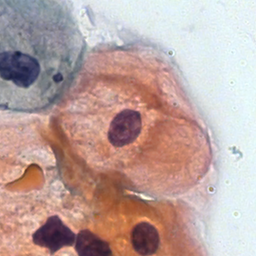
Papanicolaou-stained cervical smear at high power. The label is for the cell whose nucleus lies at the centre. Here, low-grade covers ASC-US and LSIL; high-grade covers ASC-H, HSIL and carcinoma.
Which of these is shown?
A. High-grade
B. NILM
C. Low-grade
C. Low-grade